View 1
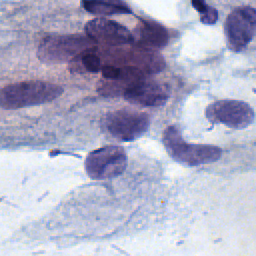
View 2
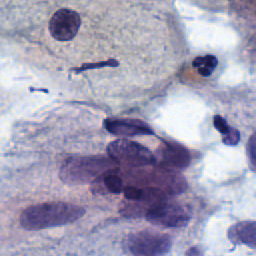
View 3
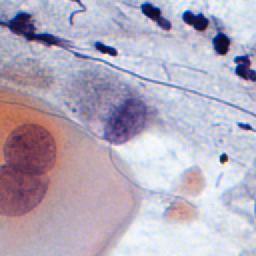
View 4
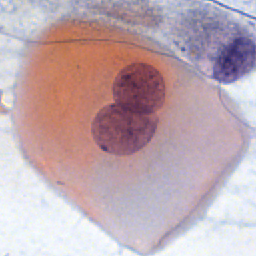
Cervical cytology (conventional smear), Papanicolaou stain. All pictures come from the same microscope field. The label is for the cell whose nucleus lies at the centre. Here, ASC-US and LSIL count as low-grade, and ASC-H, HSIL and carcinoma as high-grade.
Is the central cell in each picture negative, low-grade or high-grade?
View 1: NILM
View 2: NILM
View 3: NILM
View 4: atypical or low-grade squamous change (ASC-US or LSIL)